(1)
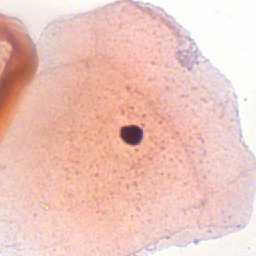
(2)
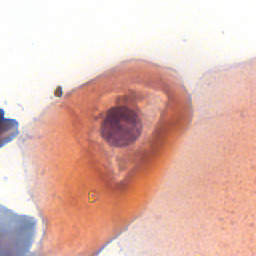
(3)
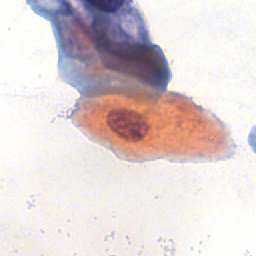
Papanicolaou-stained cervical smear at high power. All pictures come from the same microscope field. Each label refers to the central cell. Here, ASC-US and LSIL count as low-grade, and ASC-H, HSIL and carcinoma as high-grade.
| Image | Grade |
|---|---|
| 1 | negative for intraepithelial lesion or malignancy (NILM) |
| 2 | low-grade (ASC-US or LSIL) |
| 3 | negative for intraepithelial lesion or malignancy (NILM) |